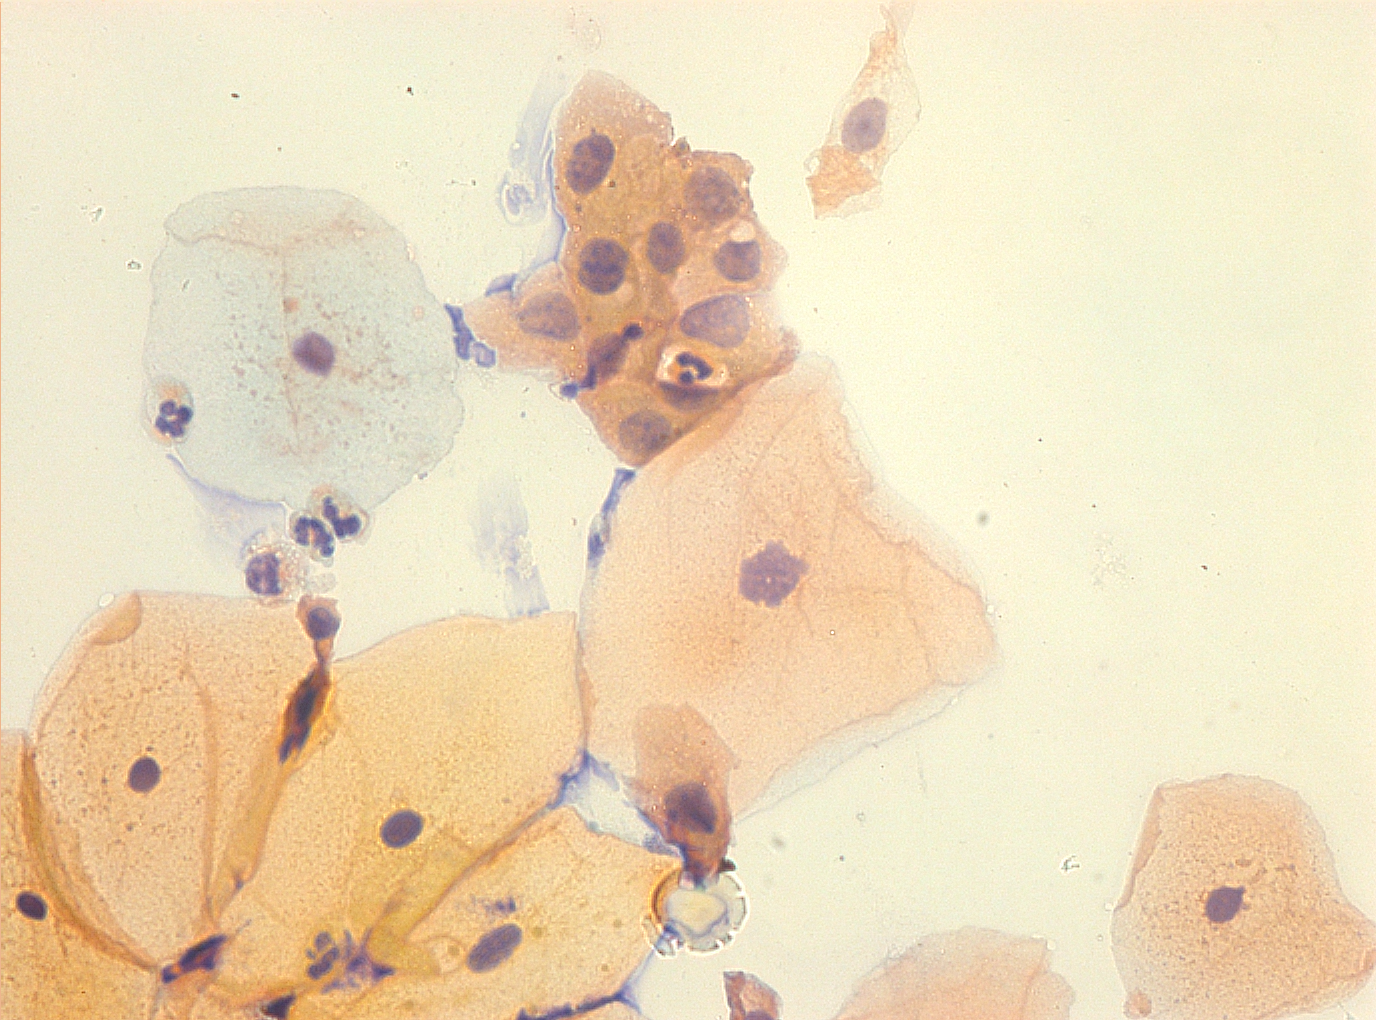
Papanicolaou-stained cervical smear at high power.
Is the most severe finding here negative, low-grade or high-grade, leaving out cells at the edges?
Low-grade (ASC-US or LSIL).
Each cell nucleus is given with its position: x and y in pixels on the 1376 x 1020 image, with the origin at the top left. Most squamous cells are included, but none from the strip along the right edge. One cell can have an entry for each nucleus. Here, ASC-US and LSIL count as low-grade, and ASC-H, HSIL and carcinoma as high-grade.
Low-grade at x=862, y=126
Low-grade at x=591, y=163
Low-grade at x=711, y=192
Low-grade at x=671, y=244
Low-grade at x=605, y=252
Low-grade at x=739, y=254
Low-grade at x=602, y=274
Low-grade at x=717, y=318
Low-grade at x=550, y=319
Low-grade at x=608, y=344
NILM at x=314, y=355
Low-grade at x=687, y=392
Low-grade at x=647, y=427
NILM at x=770, y=577
NILM at x=143, y=771
Low-grade at x=690, y=804
NILM at x=398, y=831
NILM at x=1219, y=902
NILM at x=30, y=904
NILM at x=495, y=947